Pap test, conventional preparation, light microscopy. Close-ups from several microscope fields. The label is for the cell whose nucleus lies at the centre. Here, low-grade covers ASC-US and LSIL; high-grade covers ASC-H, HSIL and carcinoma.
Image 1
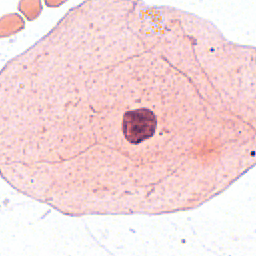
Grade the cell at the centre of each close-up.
Negative for intraepithelial lesion or malignancy (NILM).
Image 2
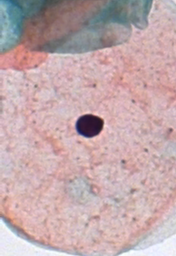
Interpretation: negative for intraepithelial lesion or malignancy (NILM).
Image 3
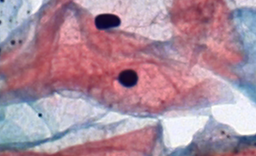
Seen here: negative for intraepithelial lesion or malignancy (NILM).
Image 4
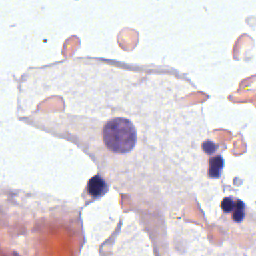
Interpretation: negative for intraepithelial lesion or malignancy (NILM).